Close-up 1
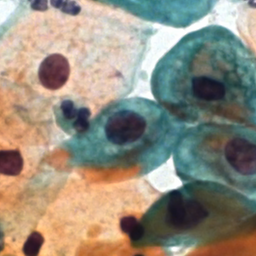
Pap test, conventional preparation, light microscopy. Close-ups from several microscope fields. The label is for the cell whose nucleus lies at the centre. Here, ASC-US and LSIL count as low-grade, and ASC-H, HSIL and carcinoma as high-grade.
Interpretation: negative for intraepithelial lesion or malignancy (NILM).
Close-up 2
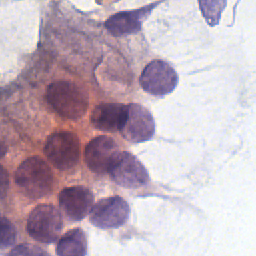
Seen here: negative for intraepithelial lesion or malignancy (NILM).
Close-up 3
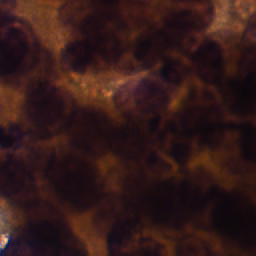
Seen here: high-grade.
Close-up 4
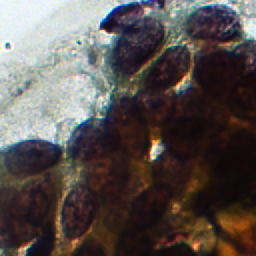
High-grade.
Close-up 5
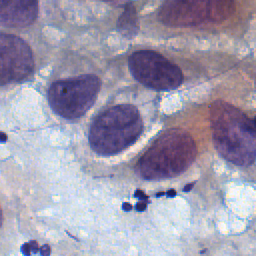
Interpretation: high-grade.
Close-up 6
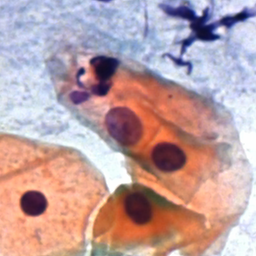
Read as negative for intraepithelial lesion or malignancy (NILM).
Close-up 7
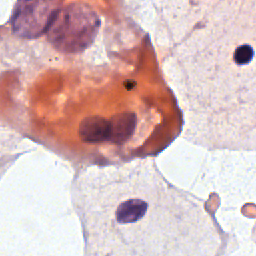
Classified as low-grade.
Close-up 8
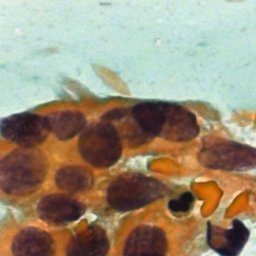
Interpretation: high-grade.